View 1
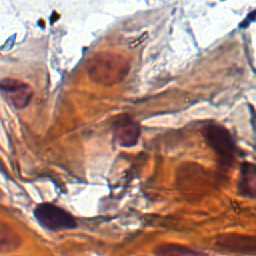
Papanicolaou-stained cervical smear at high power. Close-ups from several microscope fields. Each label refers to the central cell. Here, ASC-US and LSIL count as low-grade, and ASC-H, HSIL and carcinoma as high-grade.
Negative (NILM).
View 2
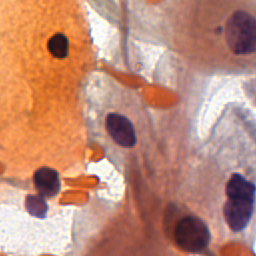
Classified as negative (NILM).
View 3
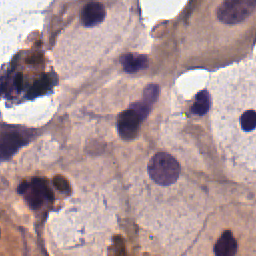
Negative (NILM).
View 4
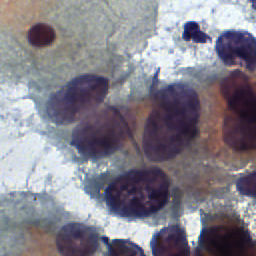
Seen here: high-grade squamous abnormality (ASC-H, HSIL or carcinoma).
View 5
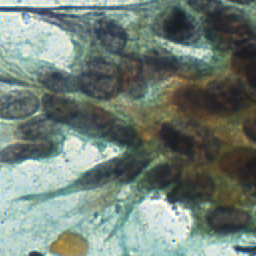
High-grade squamous abnormality (ASC-H, HSIL or carcinoma).
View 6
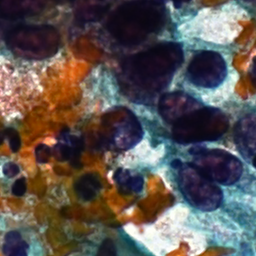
Read as high-grade squamous abnormality (ASC-H, HSIL or carcinoma).
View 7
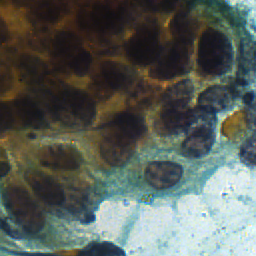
Seen here: high-grade squamous abnormality (ASC-H, HSIL or carcinoma).
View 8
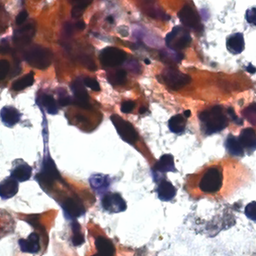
Read as high-grade squamous abnormality (ASC-H, HSIL or carcinoma).